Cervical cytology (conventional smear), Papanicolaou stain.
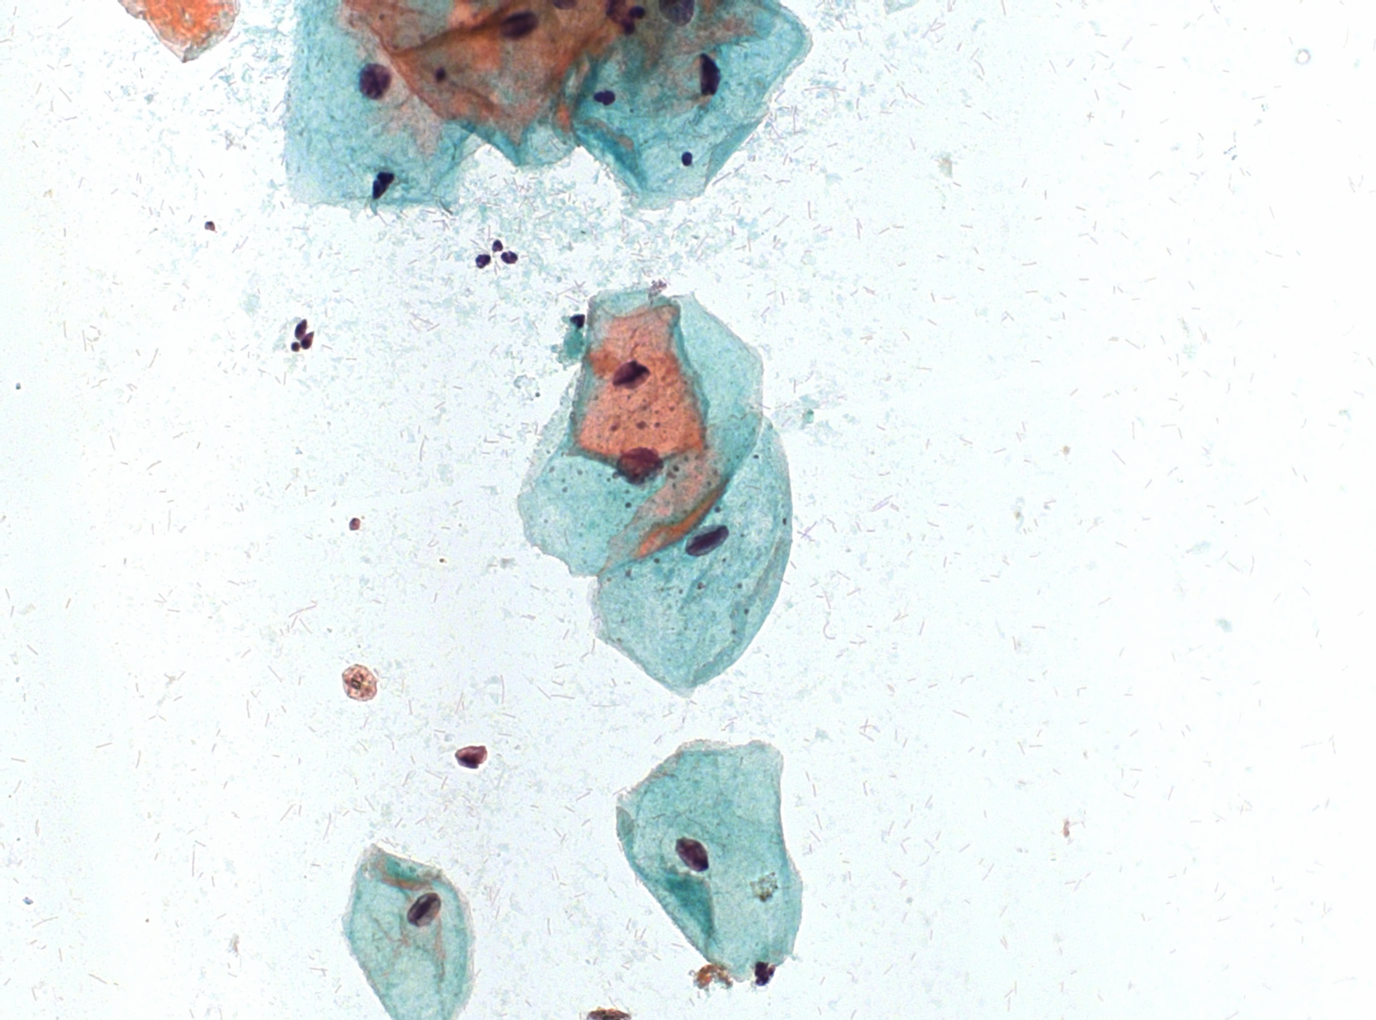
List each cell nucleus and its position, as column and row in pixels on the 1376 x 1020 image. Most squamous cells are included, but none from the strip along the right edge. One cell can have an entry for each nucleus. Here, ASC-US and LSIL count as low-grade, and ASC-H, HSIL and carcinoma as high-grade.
1. NILM: column 517, row 26
2. NILM: column 718, row 73
3. NILM: column 377, row 84
4. NILM: column 633, row 380
5. NILM: column 647, row 469
6. NILM: column 712, row 525
7. NILM: column 692, row 851
8. NILM: column 423, row 910
Highest grade among these cells: negative for intraepithelial lesion or malignancy (NILM).